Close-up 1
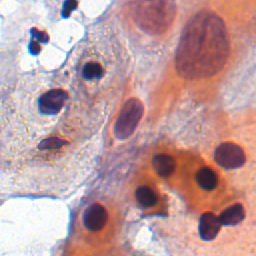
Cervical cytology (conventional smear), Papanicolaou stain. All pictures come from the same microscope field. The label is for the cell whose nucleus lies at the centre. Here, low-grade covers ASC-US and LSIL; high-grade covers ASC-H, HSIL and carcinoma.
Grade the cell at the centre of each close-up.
Classified as negative (NILM).
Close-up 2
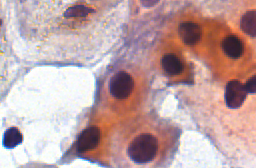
Read as negative (NILM).
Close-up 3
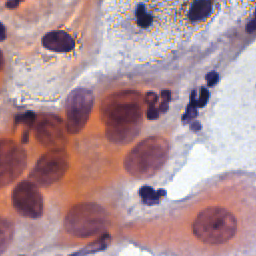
Seen here: negative (NILM).